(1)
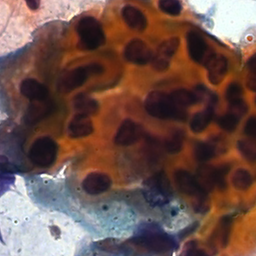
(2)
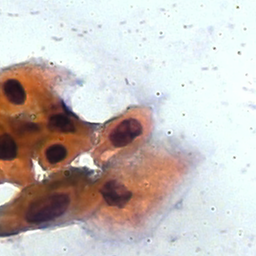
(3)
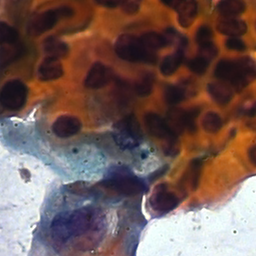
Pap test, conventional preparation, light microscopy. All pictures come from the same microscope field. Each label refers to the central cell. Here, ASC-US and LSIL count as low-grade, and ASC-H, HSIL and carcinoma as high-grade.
Image 1: atypical or low-grade squamous change (ASC-US or LSIL)
Image 2: atypical or low-grade squamous change (ASC-US or LSIL)
Image 3: atypical or low-grade squamous change (ASC-US or LSIL)